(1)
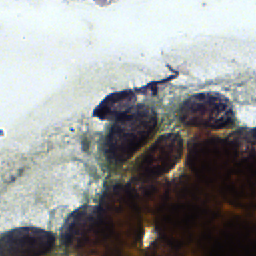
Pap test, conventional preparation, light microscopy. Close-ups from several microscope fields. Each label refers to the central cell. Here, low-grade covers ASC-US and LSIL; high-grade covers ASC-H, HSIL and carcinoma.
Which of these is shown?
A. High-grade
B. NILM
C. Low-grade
A. High-grade
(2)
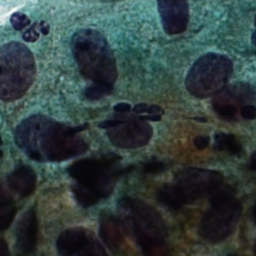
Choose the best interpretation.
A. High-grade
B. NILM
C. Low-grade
A. High-grade
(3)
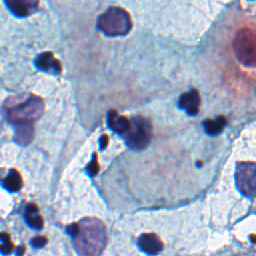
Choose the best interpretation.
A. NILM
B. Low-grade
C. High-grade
A. NILM